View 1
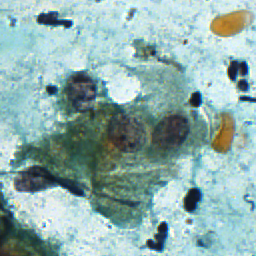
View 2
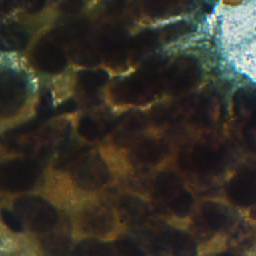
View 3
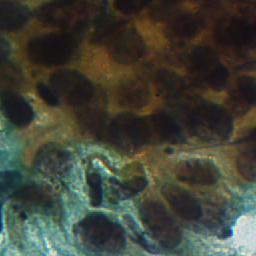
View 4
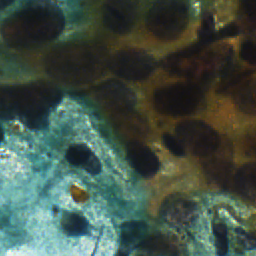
Pap test, conventional preparation, light microscopy.
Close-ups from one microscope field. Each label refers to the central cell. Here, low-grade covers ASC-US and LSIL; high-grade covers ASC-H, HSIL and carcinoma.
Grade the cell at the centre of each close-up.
View 1: atypical or low-grade squamous change (ASC-US or LSIL)
View 2: high-grade squamous abnormality (ASC-H, HSIL or carcinoma)
View 3: high-grade squamous abnormality (ASC-H, HSIL or carcinoma)
View 4: high-grade squamous abnormality (ASC-H, HSIL or carcinoma)